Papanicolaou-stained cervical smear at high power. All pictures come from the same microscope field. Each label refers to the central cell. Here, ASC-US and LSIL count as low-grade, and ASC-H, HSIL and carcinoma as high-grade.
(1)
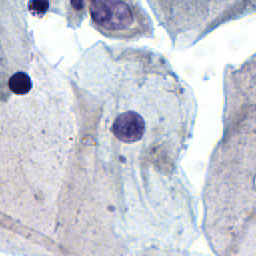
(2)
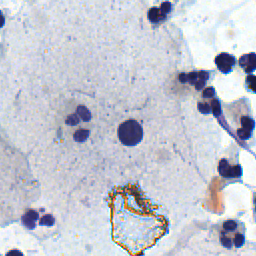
Image 1: negative (NILM)
Image 2: negative (NILM)